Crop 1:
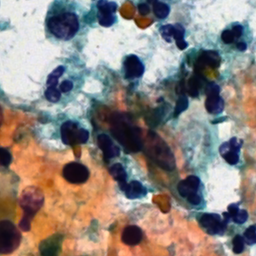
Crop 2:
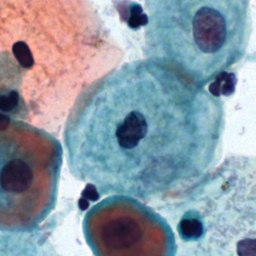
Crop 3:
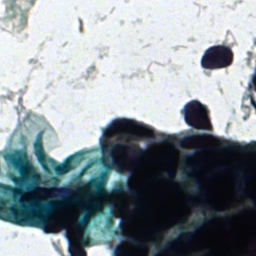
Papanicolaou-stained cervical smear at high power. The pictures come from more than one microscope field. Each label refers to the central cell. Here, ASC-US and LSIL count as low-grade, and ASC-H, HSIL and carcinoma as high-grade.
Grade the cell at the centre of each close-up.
Crop 1: high-grade
Crop 2: negative (NILM)
Crop 3: high-grade